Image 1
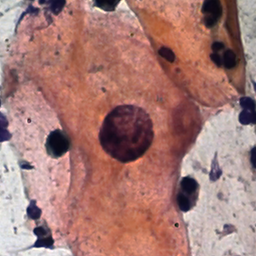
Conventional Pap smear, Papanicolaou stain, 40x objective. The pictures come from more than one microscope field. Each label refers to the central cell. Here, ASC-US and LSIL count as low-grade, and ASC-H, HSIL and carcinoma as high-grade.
Interpretation: low-grade range, ASC-US to LSIL.
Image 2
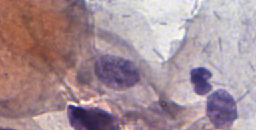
Interpretation: negative (NILM).
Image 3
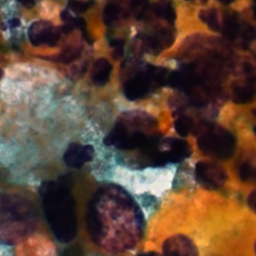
Read as high-grade (ASC-H or worse).
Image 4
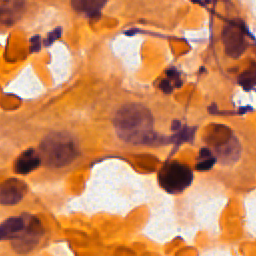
Seen here: negative (NILM).
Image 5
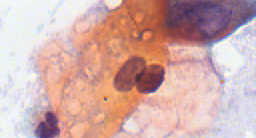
Classified as negative (NILM).
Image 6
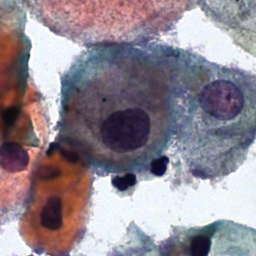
Classified as low-grade range, ASC-US to LSIL.